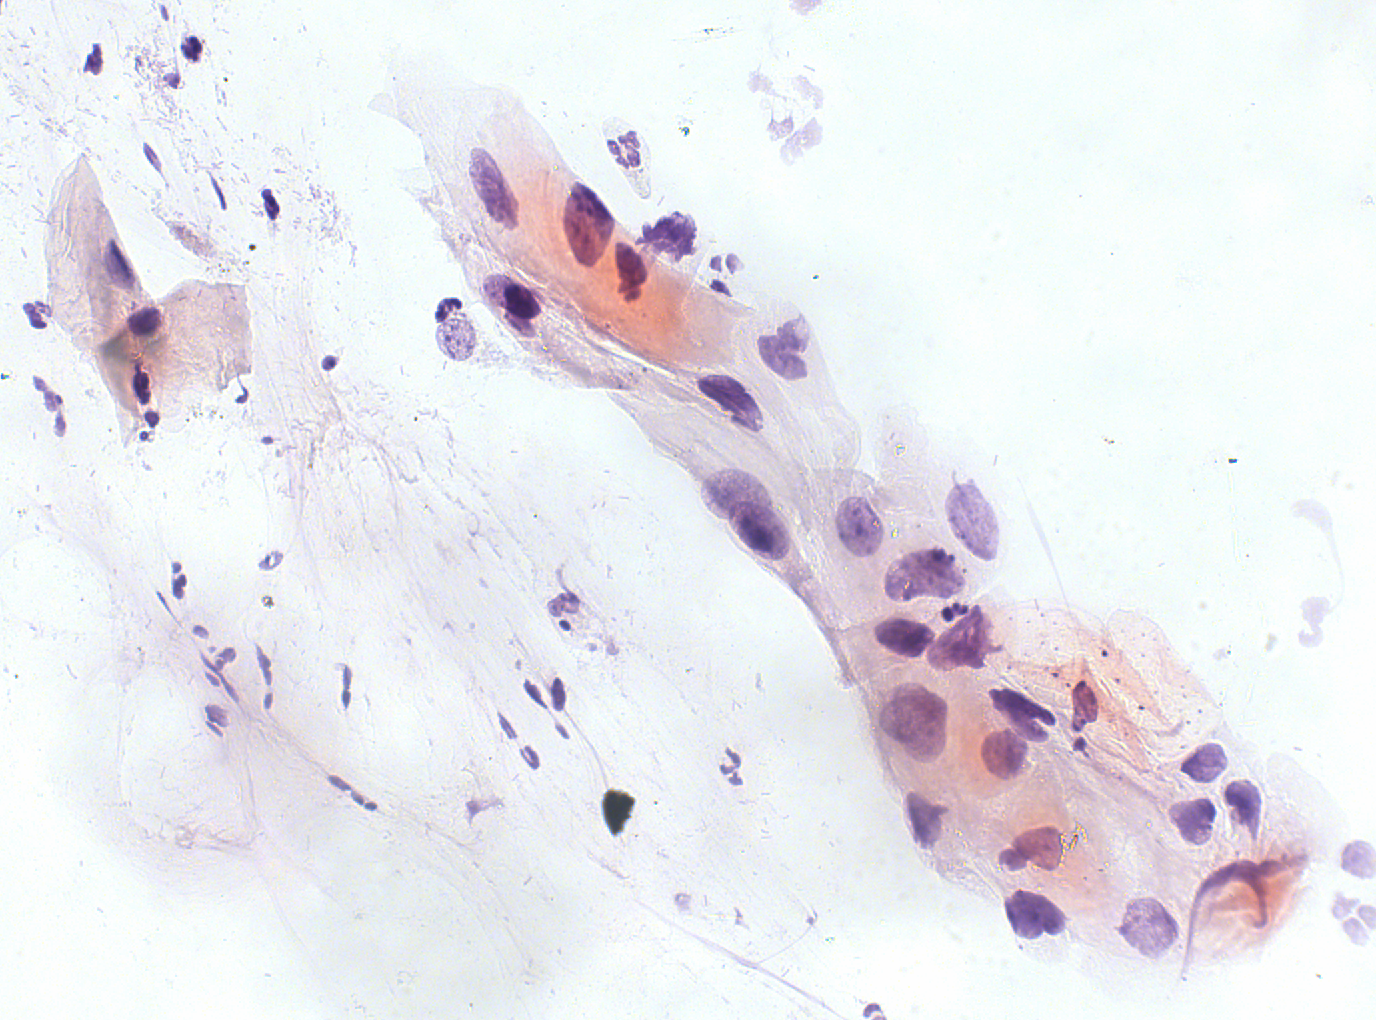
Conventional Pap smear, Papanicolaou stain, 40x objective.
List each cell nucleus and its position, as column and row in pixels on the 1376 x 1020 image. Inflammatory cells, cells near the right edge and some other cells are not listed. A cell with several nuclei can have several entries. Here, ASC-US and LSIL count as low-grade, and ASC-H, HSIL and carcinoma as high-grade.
Low-grade range, ASC-US to LSIL: column 494, row 177; column 498, row 200; column 599, row 222; column 633, row 264; column 514, row 307; column 788, row 362; column 734, row 399; column 739, row 498; column 979, row 517; column 855, row 525; column 767, row 537; column 932, row 579; column 900, row 634; column 959, row 649; column 1087, row 704; column 1023, row 712; column 907, row 719; column 927, row 732; column 1004, row 754; column 1210, row 762; column 1242, row 798; column 928, row 817; column 1188, row 822; column 1047, row 847; column 1037, row 917; column 1159, row 920
Negative for intraepithelial lesion or malignancy (NILM): column 127, row 268; column 142, row 319
Listed nuclei by grade: 26 low-grade and 2 NILM.
Most severe finding listed: low-grade range, ASC-US to LSIL.